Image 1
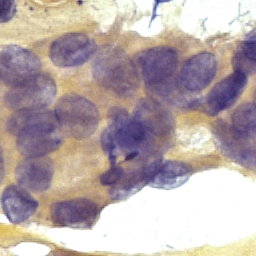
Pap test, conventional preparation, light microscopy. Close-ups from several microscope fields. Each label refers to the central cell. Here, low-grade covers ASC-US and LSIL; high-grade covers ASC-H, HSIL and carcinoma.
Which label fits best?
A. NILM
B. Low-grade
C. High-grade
A. NILM
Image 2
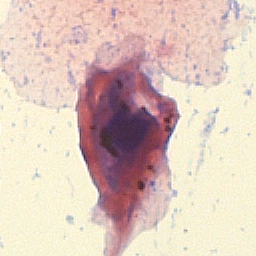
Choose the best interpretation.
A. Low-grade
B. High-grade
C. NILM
A. Low-grade